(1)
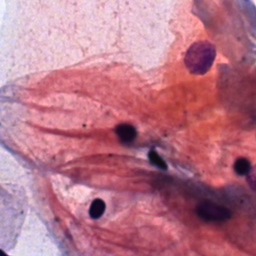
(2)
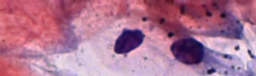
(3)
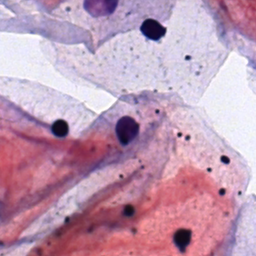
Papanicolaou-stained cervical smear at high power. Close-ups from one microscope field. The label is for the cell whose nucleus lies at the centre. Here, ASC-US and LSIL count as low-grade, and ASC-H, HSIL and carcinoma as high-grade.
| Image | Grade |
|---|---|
| 1 | NILM |
| 2 | NILM |
| 3 | NILM |